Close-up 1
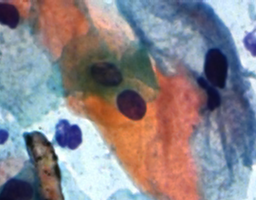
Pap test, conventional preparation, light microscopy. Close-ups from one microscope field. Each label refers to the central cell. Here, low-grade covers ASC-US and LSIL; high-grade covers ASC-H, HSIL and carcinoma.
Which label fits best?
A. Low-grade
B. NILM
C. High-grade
B. NILM
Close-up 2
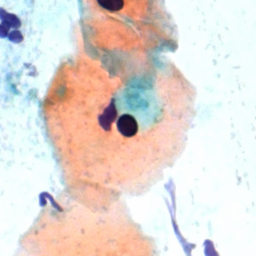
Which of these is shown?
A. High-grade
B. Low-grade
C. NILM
C. NILM
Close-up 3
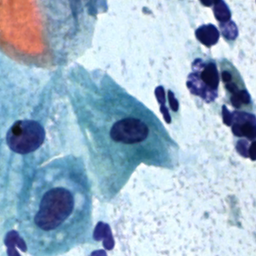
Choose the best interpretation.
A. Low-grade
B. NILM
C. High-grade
B. NILM